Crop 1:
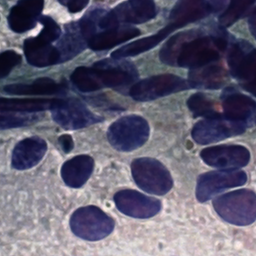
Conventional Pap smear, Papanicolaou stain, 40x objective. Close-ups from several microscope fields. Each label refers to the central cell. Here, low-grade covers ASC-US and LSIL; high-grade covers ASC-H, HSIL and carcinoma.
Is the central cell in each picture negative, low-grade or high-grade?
Interpretation: high-grade squamous abnormality (ASC-H, HSIL or carcinoma).
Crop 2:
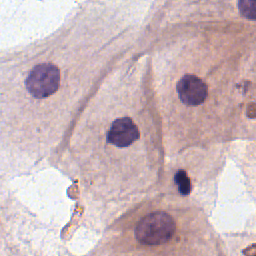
Seen here: negative for intraepithelial lesion or malignancy (NILM).
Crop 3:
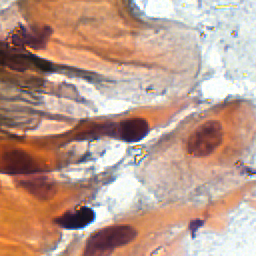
Read as negative for intraepithelial lesion or malignancy (NILM).
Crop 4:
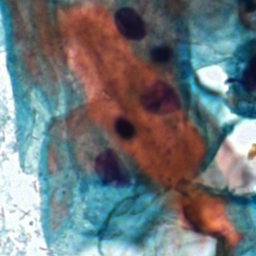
Negative for intraepithelial lesion or malignancy (NILM).
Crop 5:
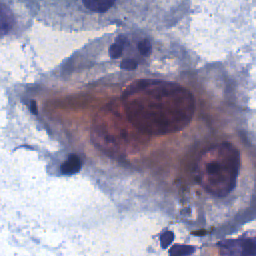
Read as low-grade (ASC-US or LSIL).